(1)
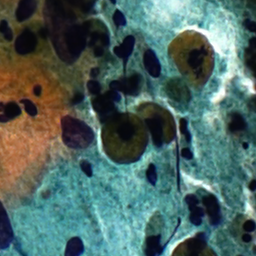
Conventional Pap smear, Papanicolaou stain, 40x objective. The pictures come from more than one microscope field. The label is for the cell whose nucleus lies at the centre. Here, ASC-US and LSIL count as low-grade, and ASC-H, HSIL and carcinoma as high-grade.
Interpretation: NILM.
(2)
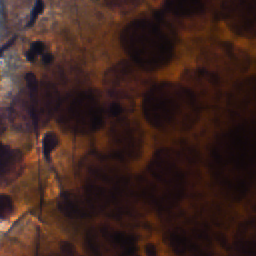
Seen here: high-grade (ASC-H or worse).
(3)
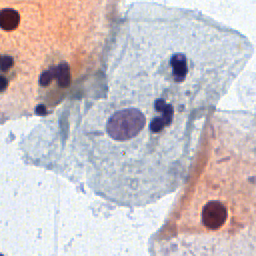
NILM.
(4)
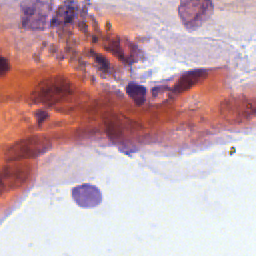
Seen here: low-grade.
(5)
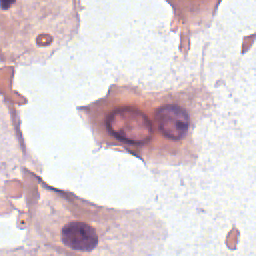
Seen here: NILM.
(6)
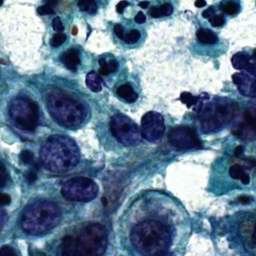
Seen here: high-grade (ASC-H or worse).